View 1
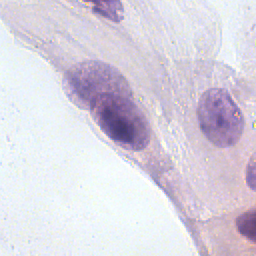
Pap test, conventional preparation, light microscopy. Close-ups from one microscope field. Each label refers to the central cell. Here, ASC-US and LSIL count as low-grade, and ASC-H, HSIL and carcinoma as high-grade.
{"grade": "low-grade"}
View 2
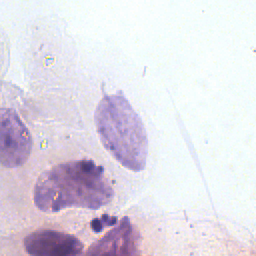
{"grade": "low-grade"}